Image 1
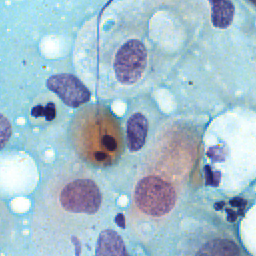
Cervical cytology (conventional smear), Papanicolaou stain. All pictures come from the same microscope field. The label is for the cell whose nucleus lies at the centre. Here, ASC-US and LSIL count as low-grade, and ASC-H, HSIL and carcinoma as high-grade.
{"grade": "NILM"}
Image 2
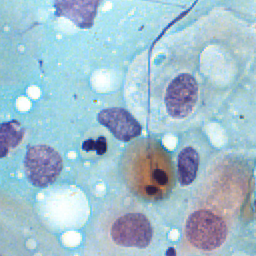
{"grade": "NILM"}
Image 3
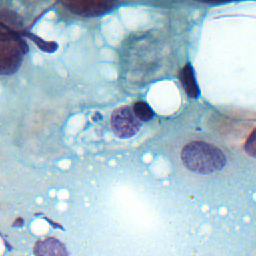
{"grade": "NILM"}
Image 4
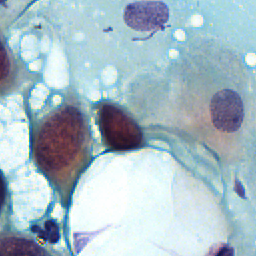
{"grade": "high-grade"}
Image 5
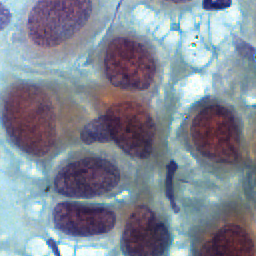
{"grade": "high-grade"}
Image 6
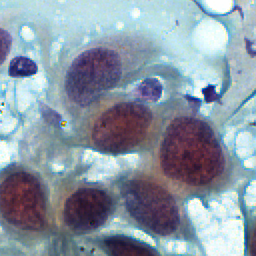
{"grade": "high-grade"}
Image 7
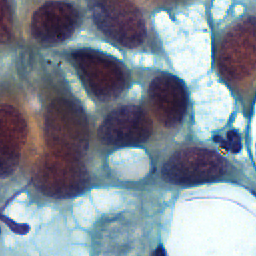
{"grade": "high-grade"}
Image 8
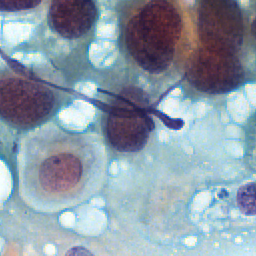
{"grade": "high-grade"}